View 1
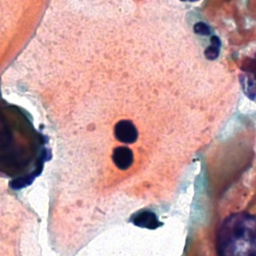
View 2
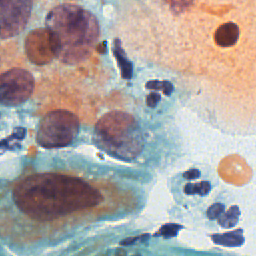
Papanicolaou-stained cervical smear at high power.
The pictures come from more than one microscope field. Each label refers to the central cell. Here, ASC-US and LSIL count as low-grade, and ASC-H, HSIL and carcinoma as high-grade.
View 1: negative (NILM)
View 2: high-grade range, ASC-H to squamous cell carcinoma